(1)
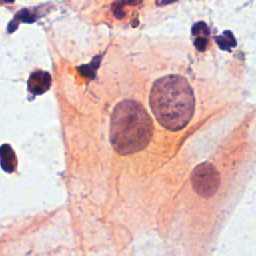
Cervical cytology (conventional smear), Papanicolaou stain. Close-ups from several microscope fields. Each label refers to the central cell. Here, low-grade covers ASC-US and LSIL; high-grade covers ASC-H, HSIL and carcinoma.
{"grade": "low-grade"}
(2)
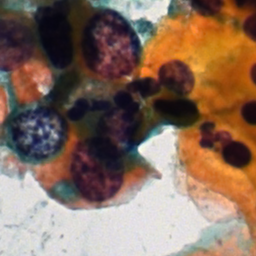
{"grade": "high-grade"}
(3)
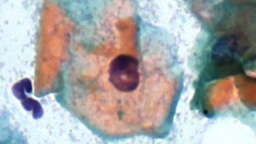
{"grade": "NILM"}
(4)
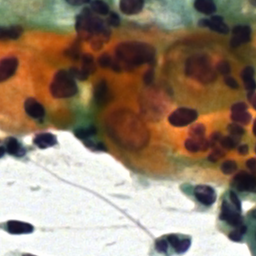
{"grade": "NILM"}
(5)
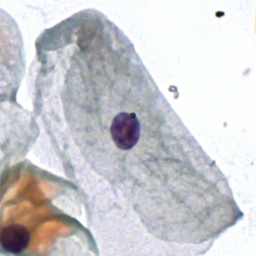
{"grade": "NILM"}